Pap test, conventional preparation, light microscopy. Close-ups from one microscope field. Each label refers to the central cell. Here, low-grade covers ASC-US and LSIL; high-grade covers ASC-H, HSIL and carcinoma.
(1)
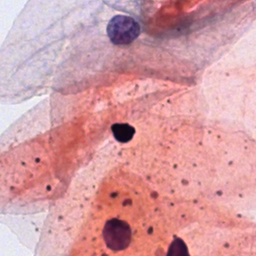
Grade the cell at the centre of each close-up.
Interpretation: negative (NILM).
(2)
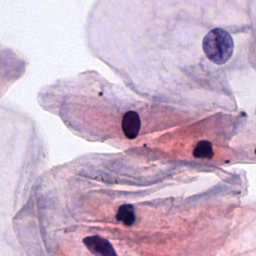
Classified as negative (NILM).
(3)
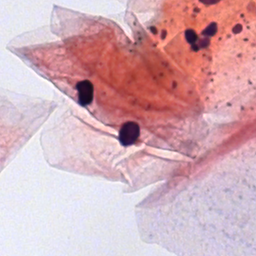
Seen here: negative (NILM).
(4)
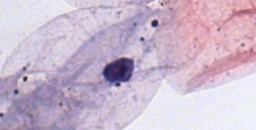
Negative (NILM).
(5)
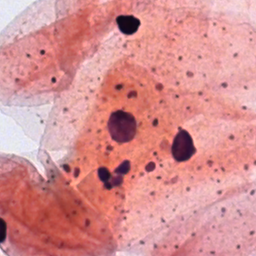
Interpretation: negative (NILM).
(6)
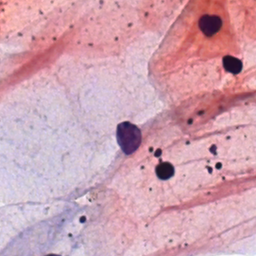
Negative (NILM).